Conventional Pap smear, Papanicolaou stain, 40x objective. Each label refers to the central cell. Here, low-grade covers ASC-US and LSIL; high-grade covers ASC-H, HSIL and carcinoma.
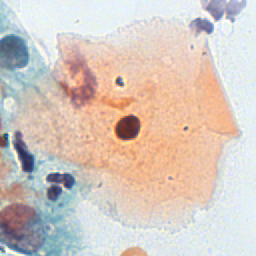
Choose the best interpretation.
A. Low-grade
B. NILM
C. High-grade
B. NILM